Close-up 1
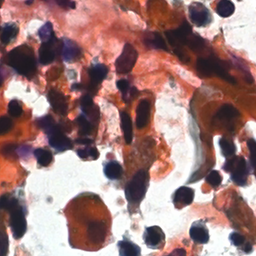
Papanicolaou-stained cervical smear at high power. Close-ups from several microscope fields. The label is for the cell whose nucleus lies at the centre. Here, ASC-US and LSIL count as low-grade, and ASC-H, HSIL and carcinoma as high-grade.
Grade: high-grade
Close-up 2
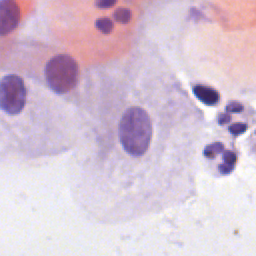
Grade: NILM
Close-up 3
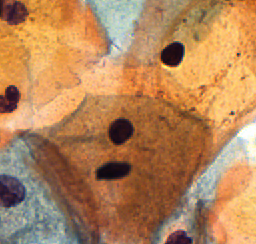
Grade: NILM
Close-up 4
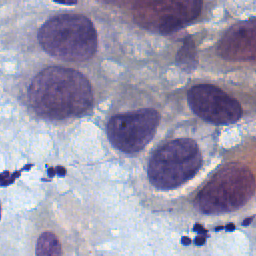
Grade: high-grade
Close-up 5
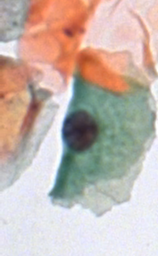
Grade: NILM